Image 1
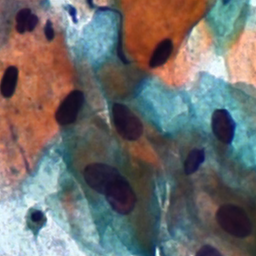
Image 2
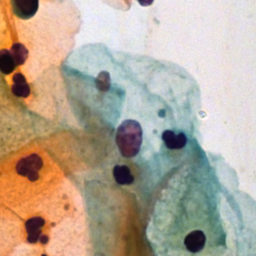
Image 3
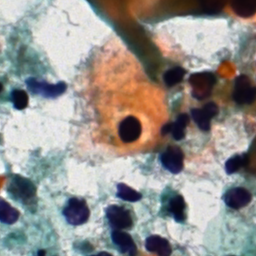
Papanicolaou-stained cervical smear at high power.
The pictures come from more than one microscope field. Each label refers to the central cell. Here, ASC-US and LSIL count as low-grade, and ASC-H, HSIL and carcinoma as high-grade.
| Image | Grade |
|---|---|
| 1 | NILM |
| 2 | NILM |
| 3 | NILM |